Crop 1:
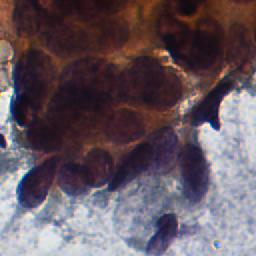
Conventional Pap smear, Papanicolaou stain, 40x objective.
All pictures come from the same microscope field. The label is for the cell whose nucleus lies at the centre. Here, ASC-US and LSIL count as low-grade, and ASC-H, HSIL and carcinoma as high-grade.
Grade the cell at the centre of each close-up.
High-grade range, ASC-H to squamous cell carcinoma.
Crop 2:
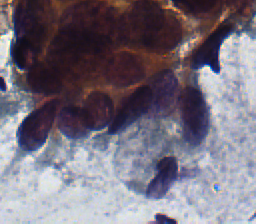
High-grade range, ASC-H to squamous cell carcinoma.
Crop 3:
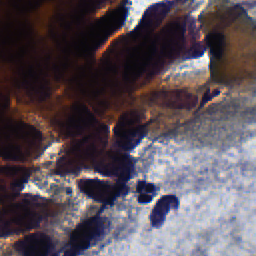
Seen here: high-grade range, ASC-H to squamous cell carcinoma.
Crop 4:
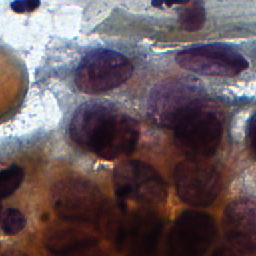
High-grade range, ASC-H to squamous cell carcinoma.
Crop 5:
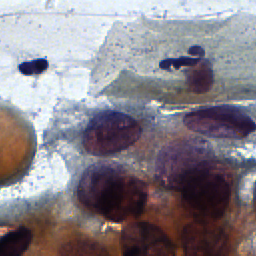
Interpretation: high-grade range, ASC-H to squamous cell carcinoma.